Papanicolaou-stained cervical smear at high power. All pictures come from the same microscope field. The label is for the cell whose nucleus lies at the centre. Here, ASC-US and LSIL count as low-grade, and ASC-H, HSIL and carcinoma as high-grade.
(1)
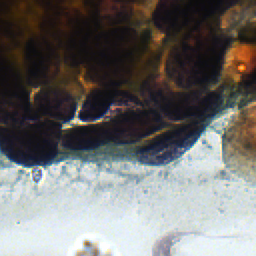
Classified as high-grade squamous abnormality (ASC-H, HSIL or carcinoma).
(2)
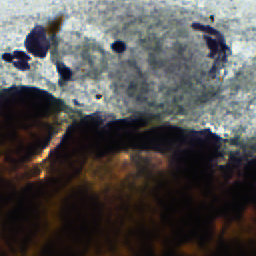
Classified as high-grade squamous abnormality (ASC-H, HSIL or carcinoma).
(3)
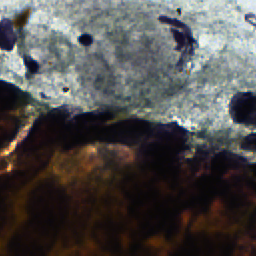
High-grade squamous abnormality (ASC-H, HSIL or carcinoma).
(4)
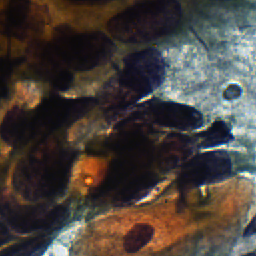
Interpretation: high-grade squamous abnormality (ASC-H, HSIL or carcinoma).
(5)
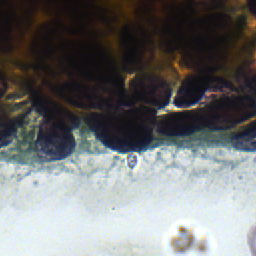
Read as high-grade squamous abnormality (ASC-H, HSIL or carcinoma).
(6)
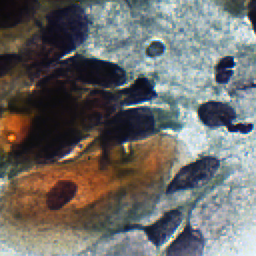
Classified as high-grade squamous abnormality (ASC-H, HSIL or carcinoma).
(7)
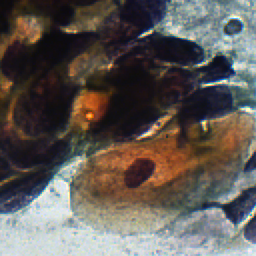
Seen here: high-grade squamous abnormality (ASC-H, HSIL or carcinoma).
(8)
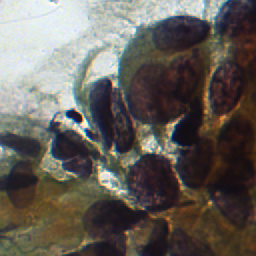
Interpretation: high-grade squamous abnormality (ASC-H, HSIL or carcinoma).